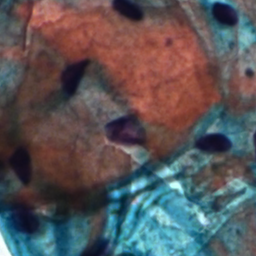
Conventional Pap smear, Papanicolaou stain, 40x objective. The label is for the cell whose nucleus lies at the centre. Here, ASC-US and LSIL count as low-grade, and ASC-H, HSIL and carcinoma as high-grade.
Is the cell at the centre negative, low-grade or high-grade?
Seen here: NILM.